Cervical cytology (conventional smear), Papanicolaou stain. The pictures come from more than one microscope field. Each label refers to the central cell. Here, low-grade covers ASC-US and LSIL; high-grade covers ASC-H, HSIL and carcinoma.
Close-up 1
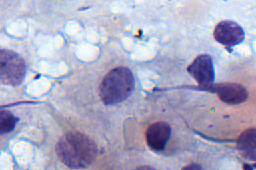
Seen here: negative for intraepithelial lesion or malignancy (NILM).
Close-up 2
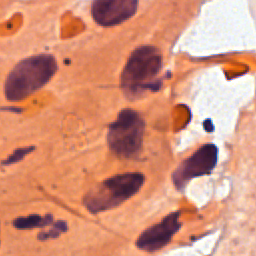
Seen here: atypical or low-grade squamous change (ASC-US or LSIL).
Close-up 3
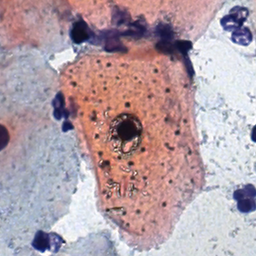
Seen here: negative for intraepithelial lesion or malignancy (NILM).
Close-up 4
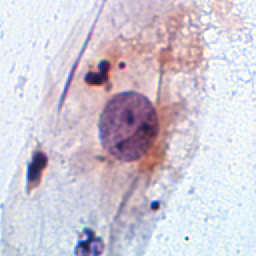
Atypical or low-grade squamous change (ASC-US or LSIL).
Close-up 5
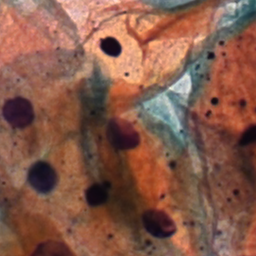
Negative for intraepithelial lesion or malignancy (NILM).
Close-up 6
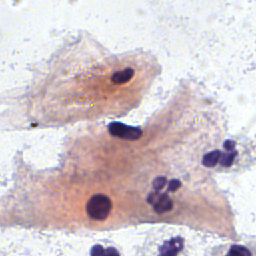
Negative for intraepithelial lesion or malignancy (NILM).